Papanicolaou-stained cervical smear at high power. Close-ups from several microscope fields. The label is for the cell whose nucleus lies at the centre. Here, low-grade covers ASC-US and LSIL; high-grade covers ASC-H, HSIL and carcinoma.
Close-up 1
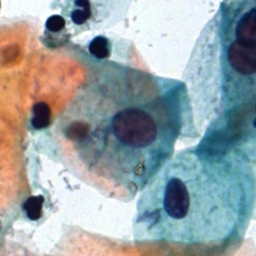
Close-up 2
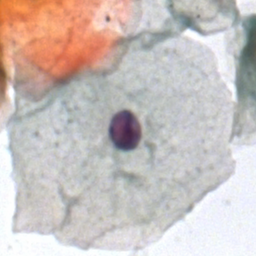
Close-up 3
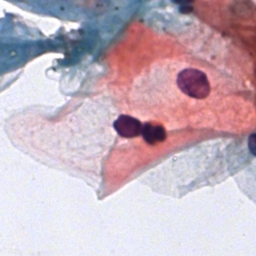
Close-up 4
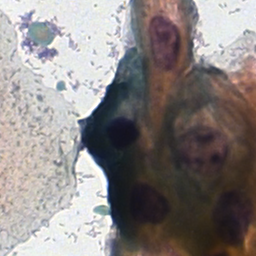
Close-up 1: negative for intraepithelial lesion or malignancy (NILM)
Close-up 2: negative for intraepithelial lesion or malignancy (NILM)
Close-up 3: negative for intraepithelial lesion or malignancy (NILM)
Close-up 4: negative for intraepithelial lesion or malignancy (NILM)